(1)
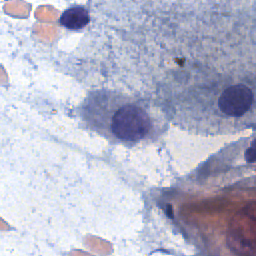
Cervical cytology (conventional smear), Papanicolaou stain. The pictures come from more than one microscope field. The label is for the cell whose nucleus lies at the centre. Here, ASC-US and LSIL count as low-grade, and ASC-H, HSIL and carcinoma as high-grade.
Classified as negative (NILM).
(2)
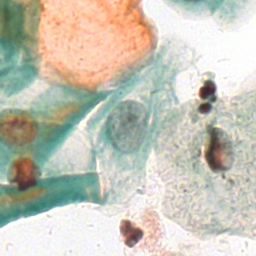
Interpretation: negative (NILM).
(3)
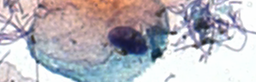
Seen here: negative (NILM).
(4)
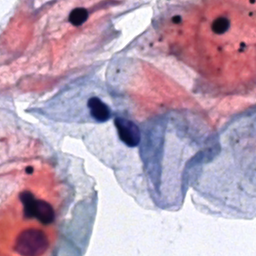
Seen here: negative (NILM).
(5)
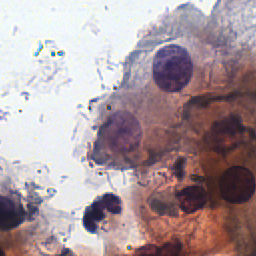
Low-grade range, ASC-US to LSIL.
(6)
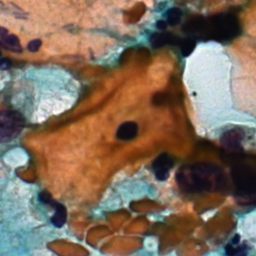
Seen here: negative (NILM).